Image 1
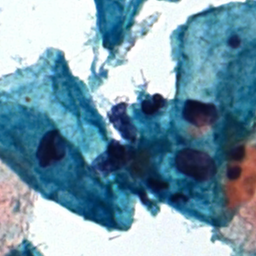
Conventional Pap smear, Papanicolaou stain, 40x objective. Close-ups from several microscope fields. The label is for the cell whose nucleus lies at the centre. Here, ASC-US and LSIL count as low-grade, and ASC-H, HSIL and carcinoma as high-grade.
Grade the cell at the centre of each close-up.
Interpretation: negative (NILM).
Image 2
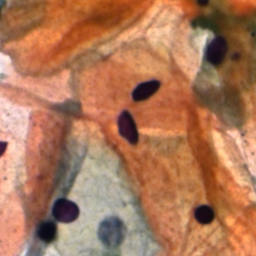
Seen here: negative (NILM).
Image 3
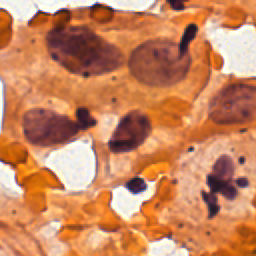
Atypical or low-grade squamous change (ASC-US or LSIL).
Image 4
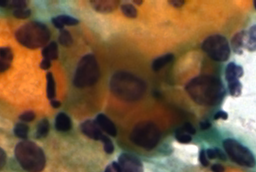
Negative (NILM).